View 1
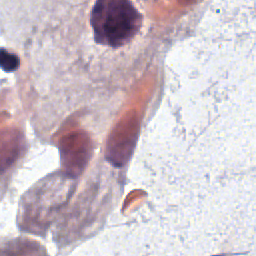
Conventional Pap smear, Papanicolaou stain, 40x objective.
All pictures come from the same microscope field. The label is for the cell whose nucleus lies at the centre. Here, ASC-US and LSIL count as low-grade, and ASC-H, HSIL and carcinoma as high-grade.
Interpretation: negative for intraepithelial lesion or malignancy (NILM).
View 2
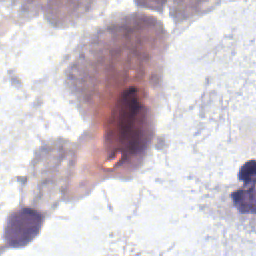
Read as low-grade (ASC-US or LSIL).
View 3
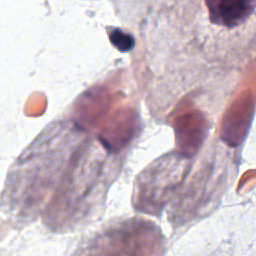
Interpretation: negative for intraepithelial lesion or malignancy (NILM).
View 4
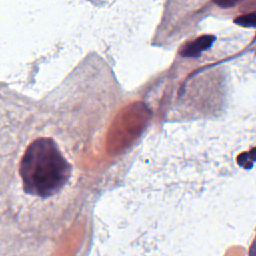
Read as negative for intraepithelial lesion or malignancy (NILM).
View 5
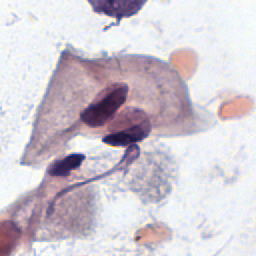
Seen here: low-grade (ASC-US or LSIL).
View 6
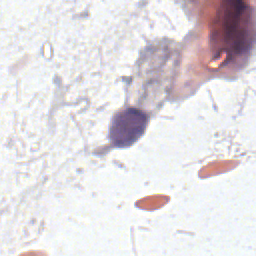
Negative for intraepithelial lesion or malignancy (NILM).
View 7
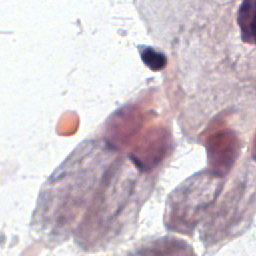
Negative for intraepithelial lesion or malignancy (NILM).
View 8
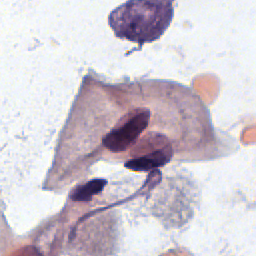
Seen here: low-grade (ASC-US or LSIL).